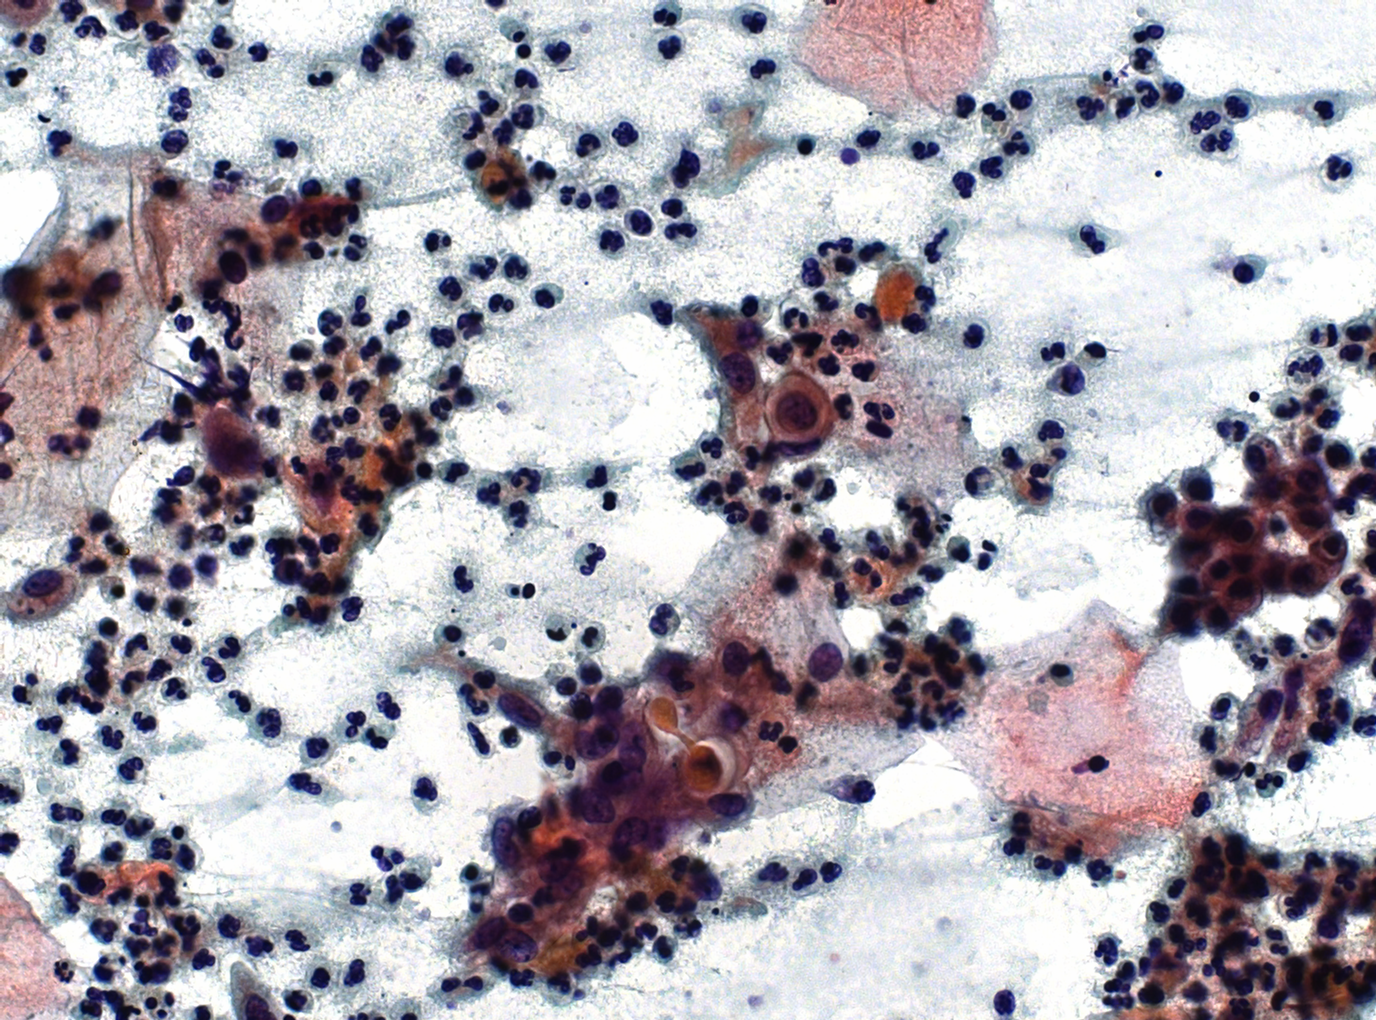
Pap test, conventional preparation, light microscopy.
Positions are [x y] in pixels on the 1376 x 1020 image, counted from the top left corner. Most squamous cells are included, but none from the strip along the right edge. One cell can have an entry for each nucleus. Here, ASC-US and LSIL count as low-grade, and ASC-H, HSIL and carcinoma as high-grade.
- [233 265]: low-grade
- [738 368]: high-grade
- [797 445]: high-grade
- [1255 458]: high-grade
- [1195 485]: high-grade
- [1159 506]: high-grade
- [1243 525]: high-grade
- [44 579]: high-grade
- [1192 580]: high-grade
- [1187 609]: high-grade
- [1219 611]: high-grade
- [730 664]: high-grade
- [827 665]: NILM
- [518 715]: high-grade
- [590 745]: high-grade
- [1098 762]: NILM
- [595 807]: high-grade
- [728 807]: high-grade
- [632 824]: high-grade
- [657 832]: high-grade
- [505 843]: high-grade
- [490 933]: high-grade
- [520 950]: high-grade
Listed nuclei by grade: 20 high-grade, 2 NILM and 1 low-grade.
Most severe finding listed: high-grade (ASC-H or worse).